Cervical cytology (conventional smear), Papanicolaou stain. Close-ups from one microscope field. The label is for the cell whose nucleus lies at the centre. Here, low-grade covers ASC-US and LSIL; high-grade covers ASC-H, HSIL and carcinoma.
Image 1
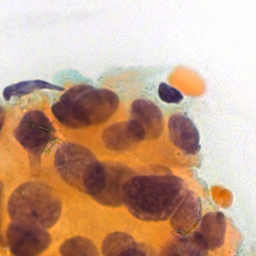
High-grade.
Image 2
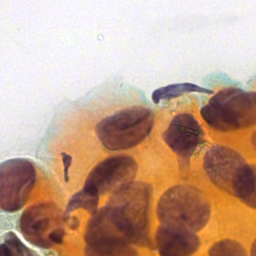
High-grade.
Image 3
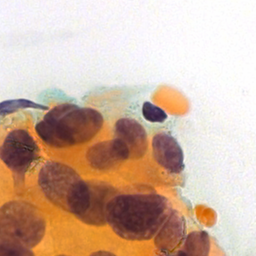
High-grade.
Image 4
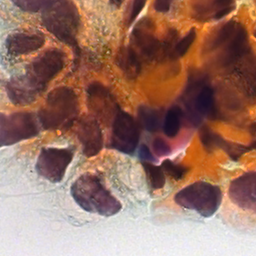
Interpretation: high-grade.
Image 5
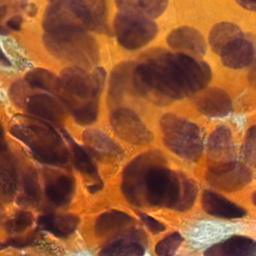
Read as high-grade.
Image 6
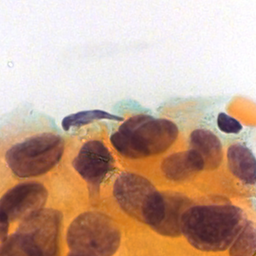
Interpretation: high-grade.